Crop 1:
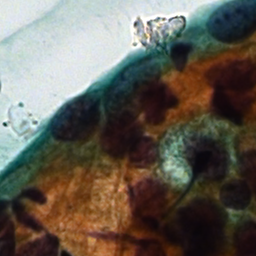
Cervical cytology (conventional smear), Papanicolaou stain.
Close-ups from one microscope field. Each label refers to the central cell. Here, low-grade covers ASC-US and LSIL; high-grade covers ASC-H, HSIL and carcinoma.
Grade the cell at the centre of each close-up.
Classified as high-grade squamous abnormality (ASC-H, HSIL or carcinoma).
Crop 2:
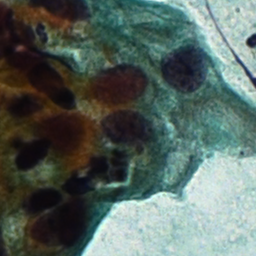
High-grade squamous abnormality (ASC-H, HSIL or carcinoma).
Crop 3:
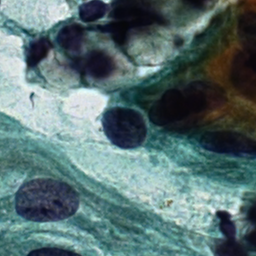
Read as high-grade squamous abnormality (ASC-H, HSIL or carcinoma).
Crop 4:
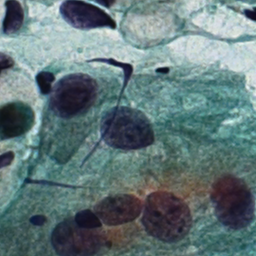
Interpretation: atypical or low-grade squamous change (ASC-US or LSIL).
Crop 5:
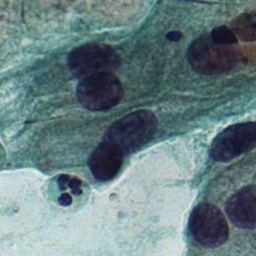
Read as atypical or low-grade squamous change (ASC-US or LSIL).